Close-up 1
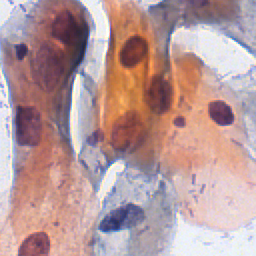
Cervical cytology (conventional smear), Papanicolaou stain.
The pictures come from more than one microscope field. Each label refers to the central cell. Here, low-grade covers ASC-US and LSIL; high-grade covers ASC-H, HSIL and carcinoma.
Interpretation: NILM.
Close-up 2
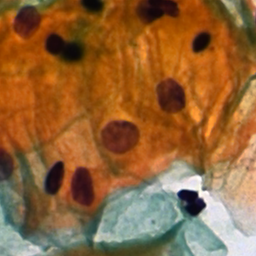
Interpretation: NILM.
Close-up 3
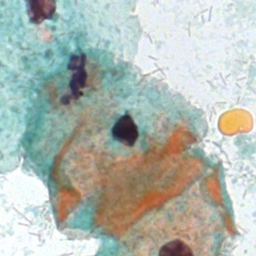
Interpretation: NILM.
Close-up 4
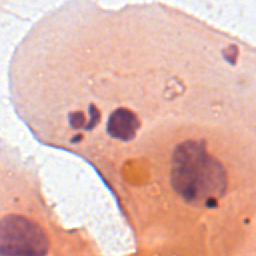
Seen here: NILM.